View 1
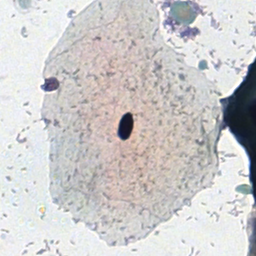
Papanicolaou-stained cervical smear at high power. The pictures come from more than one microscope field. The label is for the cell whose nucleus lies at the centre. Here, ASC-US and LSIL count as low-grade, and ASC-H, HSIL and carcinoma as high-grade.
{"grade": "NILM"}
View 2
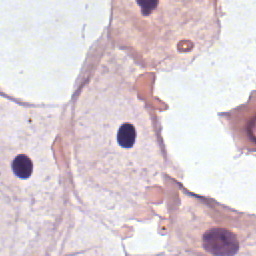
{"grade": "NILM"}
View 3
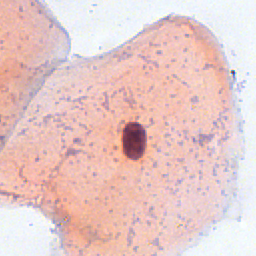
{"grade": "NILM"}
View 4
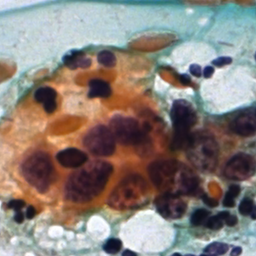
{"grade": "high-grade"}